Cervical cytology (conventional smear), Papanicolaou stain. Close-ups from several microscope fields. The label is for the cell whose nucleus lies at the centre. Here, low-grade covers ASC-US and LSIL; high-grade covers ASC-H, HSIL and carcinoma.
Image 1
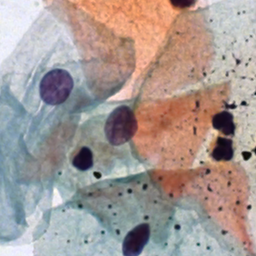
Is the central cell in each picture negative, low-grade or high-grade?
Read as negative for intraepithelial lesion or malignancy (NILM).
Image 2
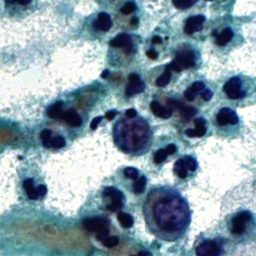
Read as high-grade.
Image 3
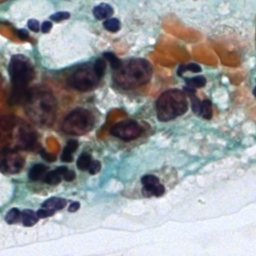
Classified as high-grade.
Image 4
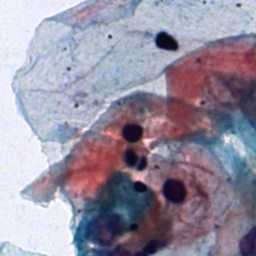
Classified as negative for intraepithelial lesion or malignancy (NILM).
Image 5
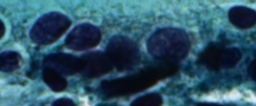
Read as high-grade.